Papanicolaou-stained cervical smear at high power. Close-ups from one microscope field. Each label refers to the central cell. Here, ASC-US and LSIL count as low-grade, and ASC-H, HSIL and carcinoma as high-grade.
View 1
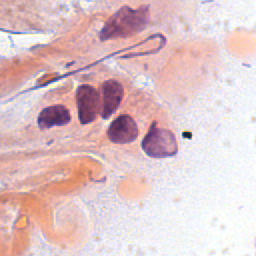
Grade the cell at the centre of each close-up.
Read as negative (NILM).
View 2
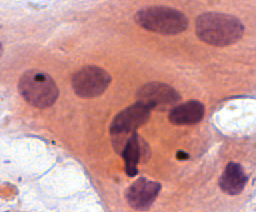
Classified as negative (NILM).
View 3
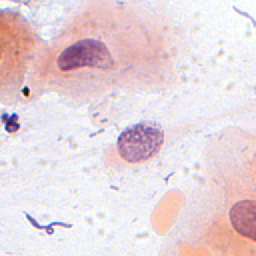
Negative (NILM).
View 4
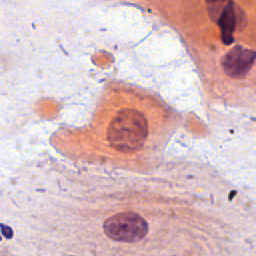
Read as negative (NILM).
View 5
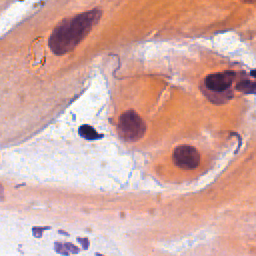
Seen here: negative (NILM).
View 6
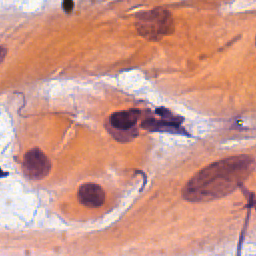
Classified as negative (NILM).